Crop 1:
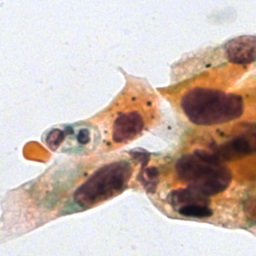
Pap test, conventional preparation, light microscopy.
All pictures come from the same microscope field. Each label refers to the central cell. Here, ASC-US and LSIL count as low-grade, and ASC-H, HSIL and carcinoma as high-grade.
{"grade": "high-grade"}
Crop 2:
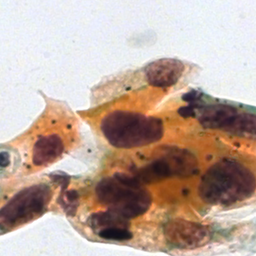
{"grade": "high-grade"}
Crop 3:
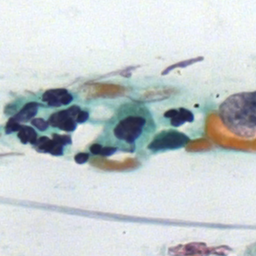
{"grade": "NILM"}
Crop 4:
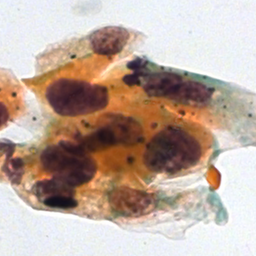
{"grade": "high-grade"}
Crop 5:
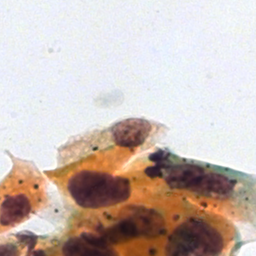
{"grade": "high-grade"}